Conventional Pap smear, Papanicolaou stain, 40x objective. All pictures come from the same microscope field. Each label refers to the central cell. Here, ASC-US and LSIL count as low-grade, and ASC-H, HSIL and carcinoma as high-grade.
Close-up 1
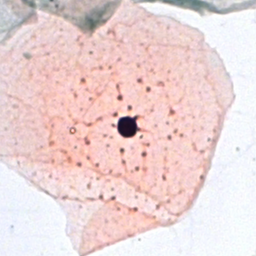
Classified as negative (NILM).
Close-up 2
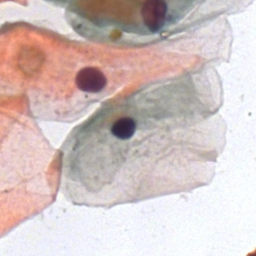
Seen here: negative (NILM).
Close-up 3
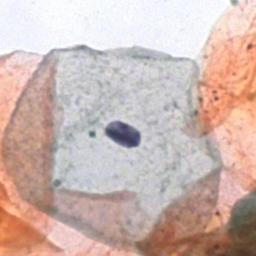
Negative (NILM).